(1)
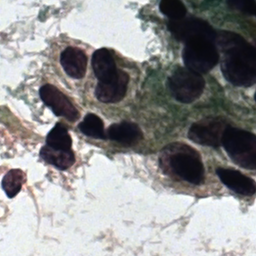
Conventional Pap smear, Papanicolaou stain, 40x objective.
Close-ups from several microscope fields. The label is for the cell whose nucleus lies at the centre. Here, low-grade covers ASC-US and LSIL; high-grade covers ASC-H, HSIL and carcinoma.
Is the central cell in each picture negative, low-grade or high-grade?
Interpretation: high-grade (ASC-H or worse).
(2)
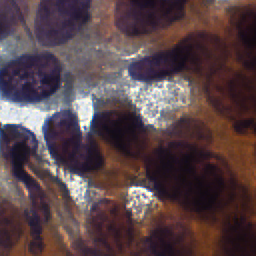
Interpretation: high-grade (ASC-H or worse).
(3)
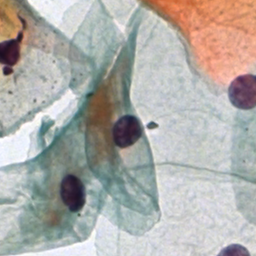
Classified as negative (NILM).
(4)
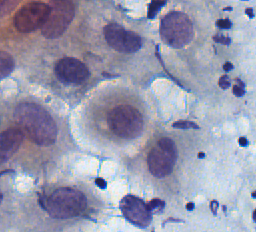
Classified as negative (NILM).
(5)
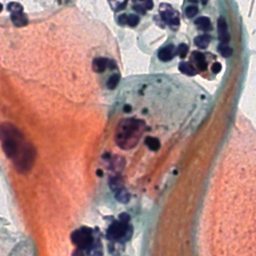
Read as negative (NILM).